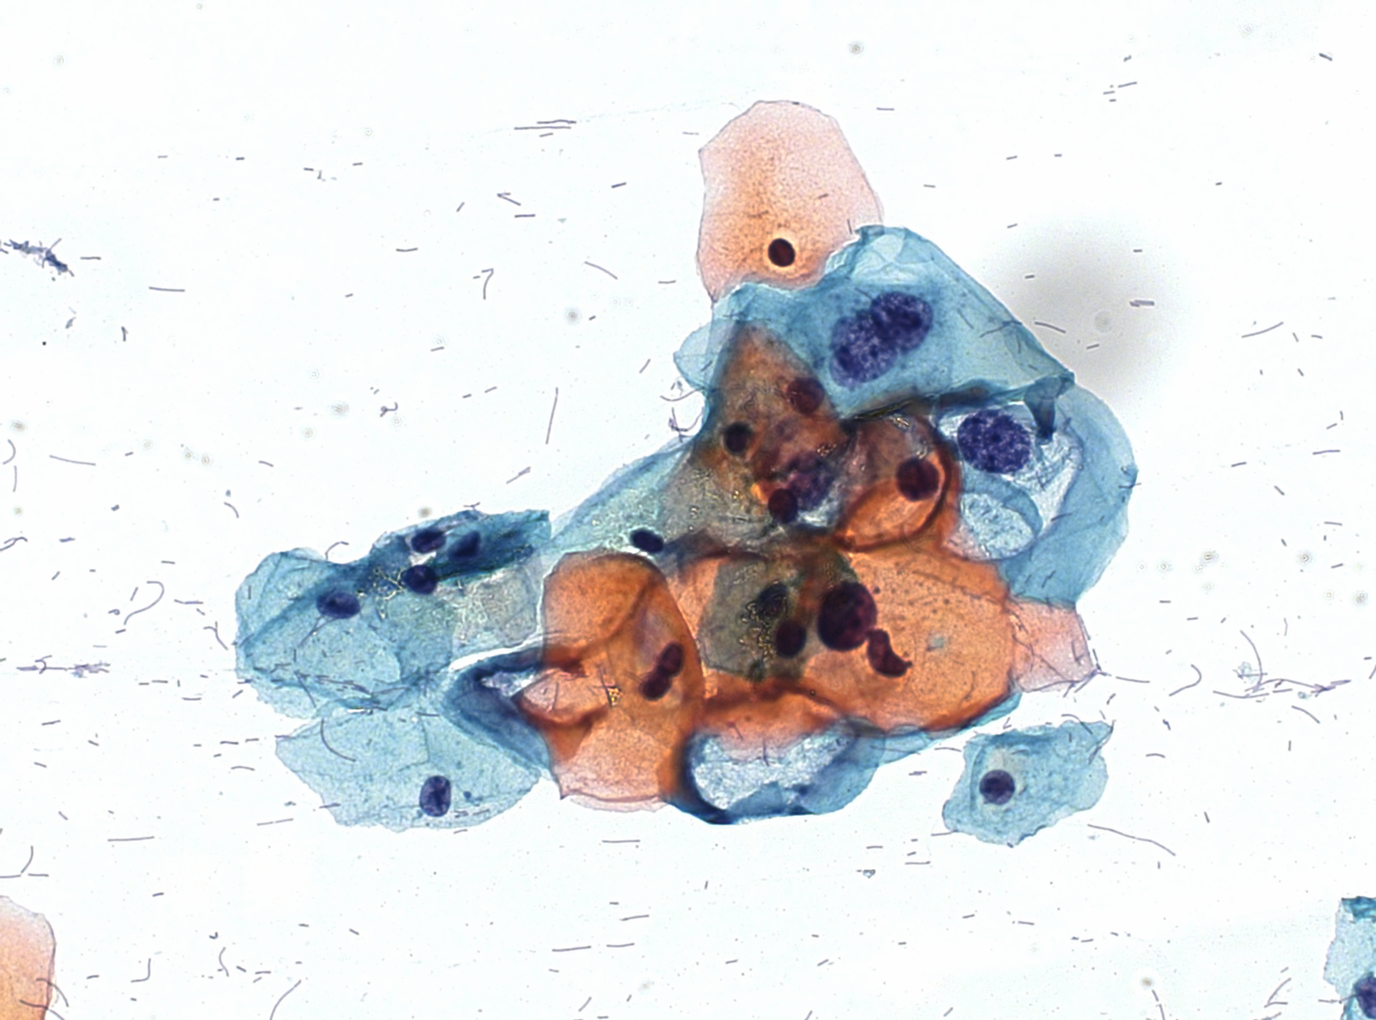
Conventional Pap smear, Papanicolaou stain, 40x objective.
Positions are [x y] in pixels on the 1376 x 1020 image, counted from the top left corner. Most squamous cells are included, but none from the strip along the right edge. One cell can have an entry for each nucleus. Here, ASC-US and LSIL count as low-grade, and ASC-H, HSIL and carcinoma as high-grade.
1. NILM: [784 248]
2. Low-grade: [902 319]
3. Low-grade: [864 350]
4. NILM: [808 393]
5. NILM: [743 436]
6. Low-grade: [994 441]
7. Low-grade: [921 479]
8. Low-grade: [811 480]
9. NILM: [432 536]
10. NILM: [468 542]
11. NILM: [651 542]
12. NILM: [421 575]
13. NILM: [339 602]
14. NILM: [772 604]
15. Low-grade: [849 610]
16. NILM: [790 637]
17. Low-grade: [675 656]
18. Low-grade: [886 661]
19. Low-grade: [660 683]
20. NILM: [1000 788]
21. NILM: [441 791]
Listed nuclei by grade: 12 NILM and 9 low-grade.
Most severe finding listed: atypical or low-grade squamous change (ASC-US or LSIL).